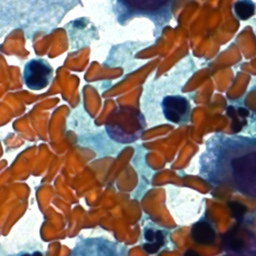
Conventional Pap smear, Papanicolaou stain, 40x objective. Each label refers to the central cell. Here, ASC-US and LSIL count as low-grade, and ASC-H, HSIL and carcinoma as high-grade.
Negative for intraepithelial lesion or malignancy (NILM).